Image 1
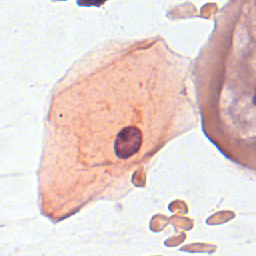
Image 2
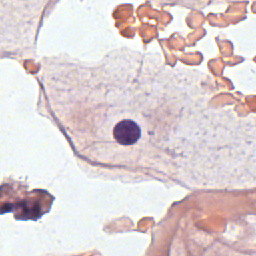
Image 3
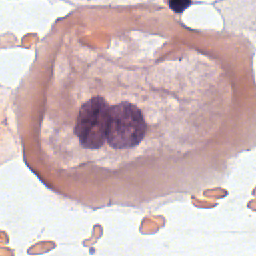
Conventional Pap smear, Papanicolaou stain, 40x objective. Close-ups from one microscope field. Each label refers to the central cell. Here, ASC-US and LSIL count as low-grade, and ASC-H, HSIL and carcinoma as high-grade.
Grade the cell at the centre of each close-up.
Image 1: negative for intraepithelial lesion or malignancy (NILM)
Image 2: negative for intraepithelial lesion or malignancy (NILM)
Image 3: low-grade range, ASC-US to LSIL